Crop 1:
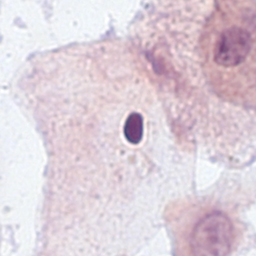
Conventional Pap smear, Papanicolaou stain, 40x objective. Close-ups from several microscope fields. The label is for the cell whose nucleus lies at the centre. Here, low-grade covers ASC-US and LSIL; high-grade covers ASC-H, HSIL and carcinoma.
NILM.
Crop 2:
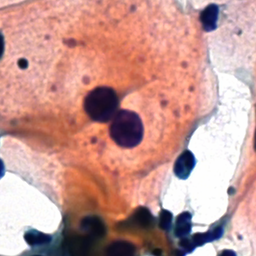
Read as atypical or low-grade squamous change (ASC-US or LSIL).
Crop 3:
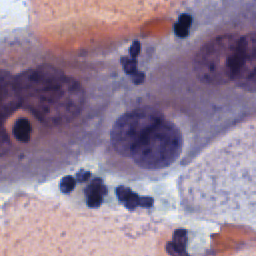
Atypical or low-grade squamous change (ASC-US or LSIL).
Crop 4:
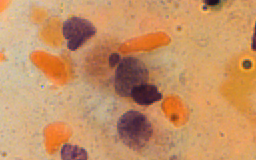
Read as NILM.
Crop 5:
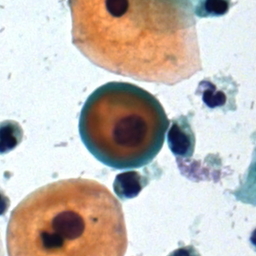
Interpretation: NILM.
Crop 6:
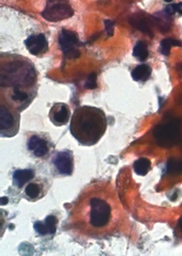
Classified as high-grade.